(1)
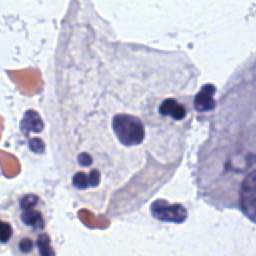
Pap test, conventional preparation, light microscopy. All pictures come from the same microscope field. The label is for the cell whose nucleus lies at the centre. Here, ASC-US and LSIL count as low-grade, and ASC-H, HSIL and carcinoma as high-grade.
Interpretation: negative for intraepithelial lesion or malignancy (NILM).
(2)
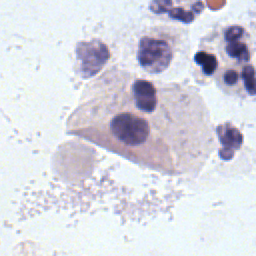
Negative for intraepithelial lesion or malignancy (NILM).
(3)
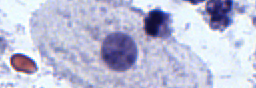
Read as negative for intraepithelial lesion or malignancy (NILM).